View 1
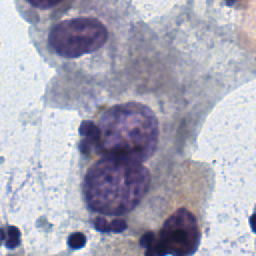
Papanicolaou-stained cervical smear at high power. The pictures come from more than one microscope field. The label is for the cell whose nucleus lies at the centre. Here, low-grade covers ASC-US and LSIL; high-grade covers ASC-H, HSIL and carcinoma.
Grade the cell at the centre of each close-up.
Interpretation: low-grade.
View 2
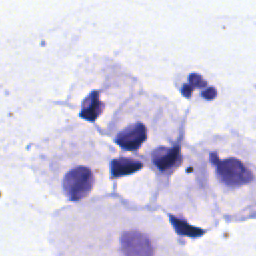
Interpretation: NILM.
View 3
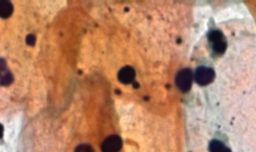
Classified as NILM.
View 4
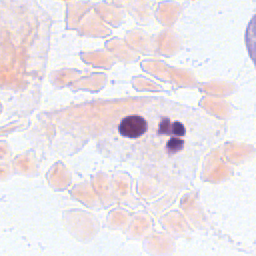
Interpretation: NILM.
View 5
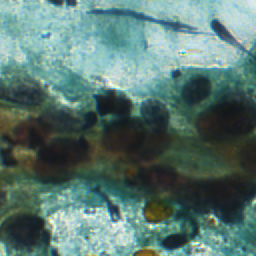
Seen here: high-grade squamous abnormality (ASC-H, HSIL or carcinoma).